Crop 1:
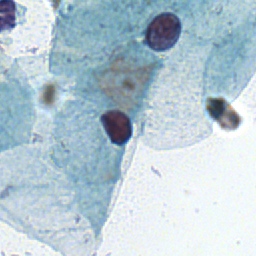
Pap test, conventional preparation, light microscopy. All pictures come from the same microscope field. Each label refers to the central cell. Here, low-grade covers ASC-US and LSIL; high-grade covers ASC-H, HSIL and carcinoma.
Negative for intraepithelial lesion or malignancy (NILM).
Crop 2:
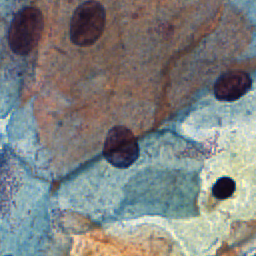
Interpretation: negative for intraepithelial lesion or malignancy (NILM).
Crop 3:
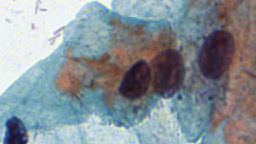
Interpretation: negative for intraepithelial lesion or malignancy (NILM).
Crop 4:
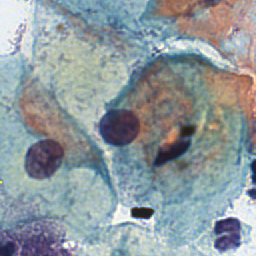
Classified as negative for intraepithelial lesion or malignancy (NILM).
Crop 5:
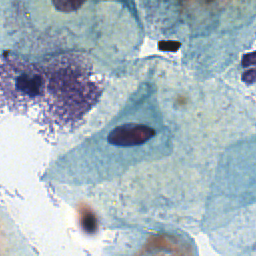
Seen here: negative for intraepithelial lesion or malignancy (NILM).
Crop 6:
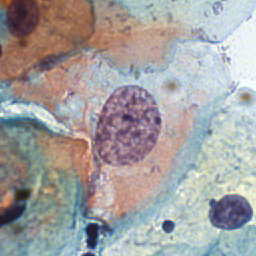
Interpretation: atypical or low-grade squamous change (ASC-US or LSIL).